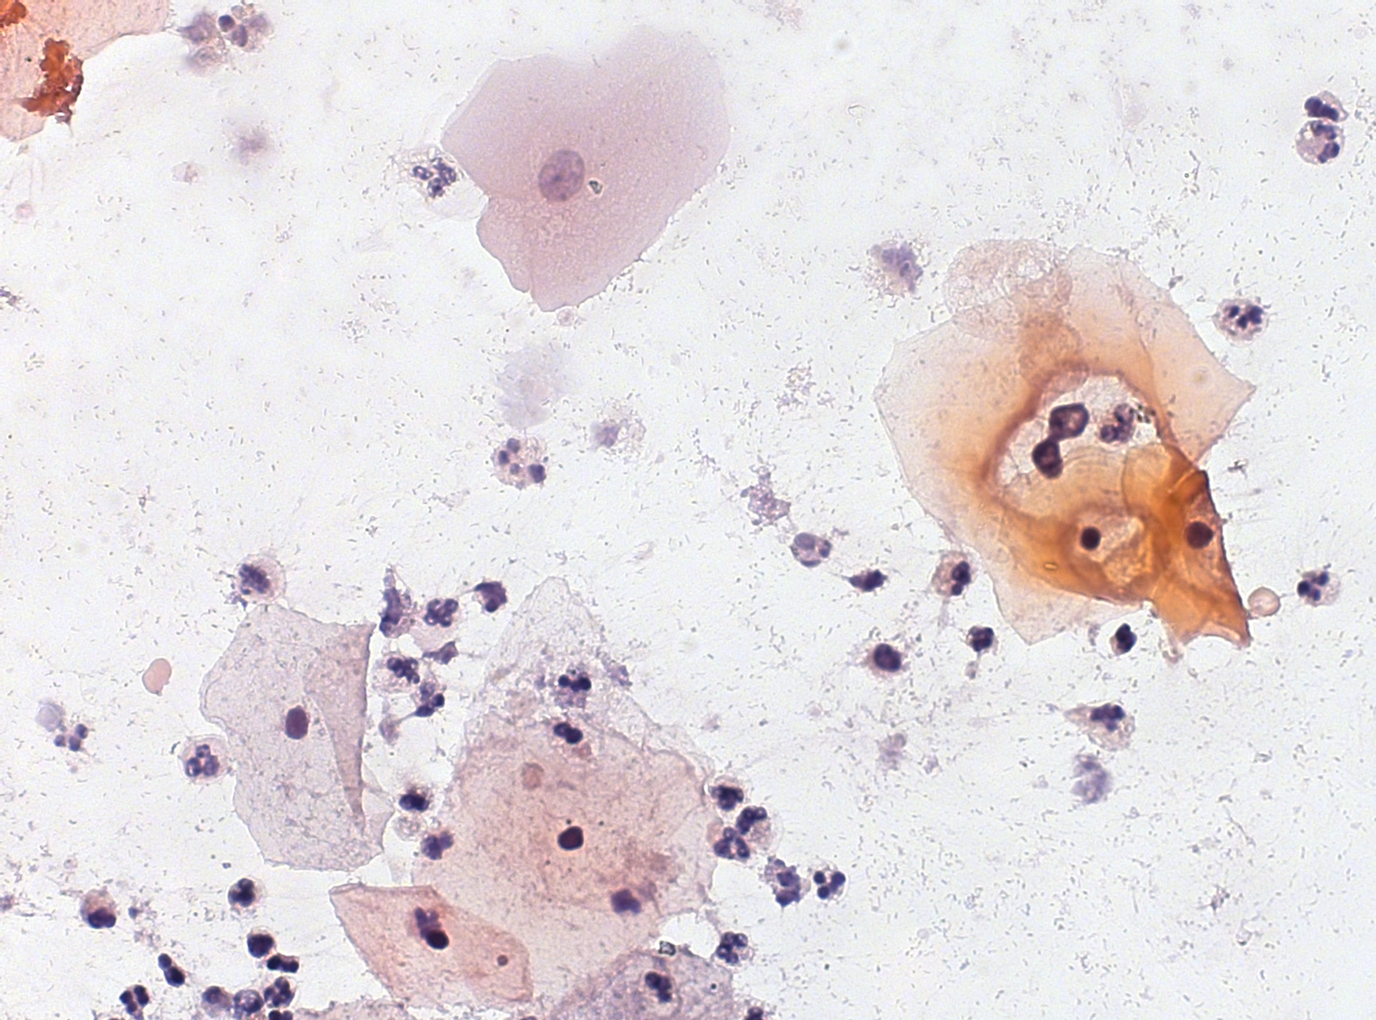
Pap test, conventional preparation, light microscopy.
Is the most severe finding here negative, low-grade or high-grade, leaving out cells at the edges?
Low-grade range, ASC-US to LSIL.
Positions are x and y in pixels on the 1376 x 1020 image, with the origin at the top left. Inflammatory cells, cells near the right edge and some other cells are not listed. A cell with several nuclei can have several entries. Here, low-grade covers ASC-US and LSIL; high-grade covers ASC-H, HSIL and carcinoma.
- x=563, y=173: NILM
- x=1065, y=417: low-grade
- x=1050, y=456: low-grade
- x=1087, y=539: NILM
- x=1197, y=540: NILM
- x=292, y=721: NILM
- x=567, y=730: NILM
- x=573, y=836: NILM
- x=438, y=938: NILM
Listed nuclei by grade: 7 NILM and 2 low-grade.